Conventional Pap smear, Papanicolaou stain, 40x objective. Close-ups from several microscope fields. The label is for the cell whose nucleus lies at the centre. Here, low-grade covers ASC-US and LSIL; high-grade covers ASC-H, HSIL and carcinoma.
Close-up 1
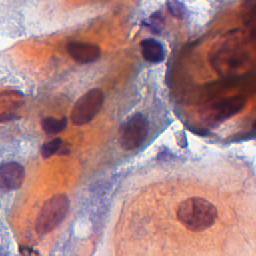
Interpretation: NILM.
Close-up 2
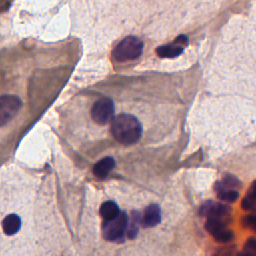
Seen here: NILM.
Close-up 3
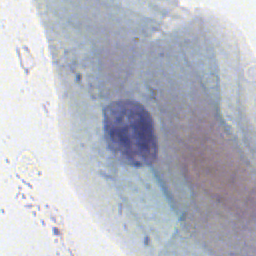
Seen here: low-grade (ASC-US or LSIL).
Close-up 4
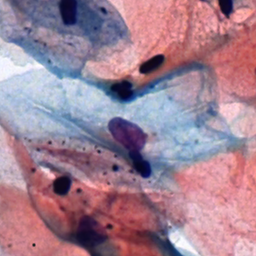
NILM.
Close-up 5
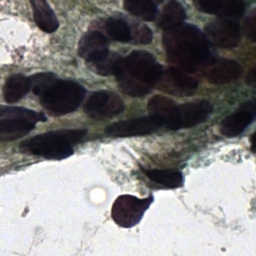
Interpretation: high-grade (ASC-H or worse).